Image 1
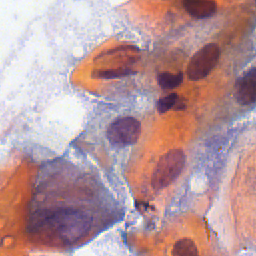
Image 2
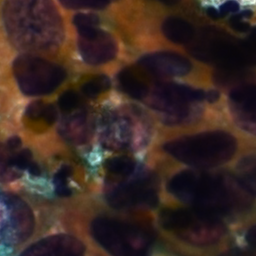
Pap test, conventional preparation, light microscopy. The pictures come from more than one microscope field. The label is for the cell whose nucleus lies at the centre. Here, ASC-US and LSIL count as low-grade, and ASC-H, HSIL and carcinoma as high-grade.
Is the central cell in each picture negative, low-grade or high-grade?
Image 1: negative for intraepithelial lesion or malignancy (NILM)
Image 2: high-grade range, ASC-H to squamous cell carcinoma